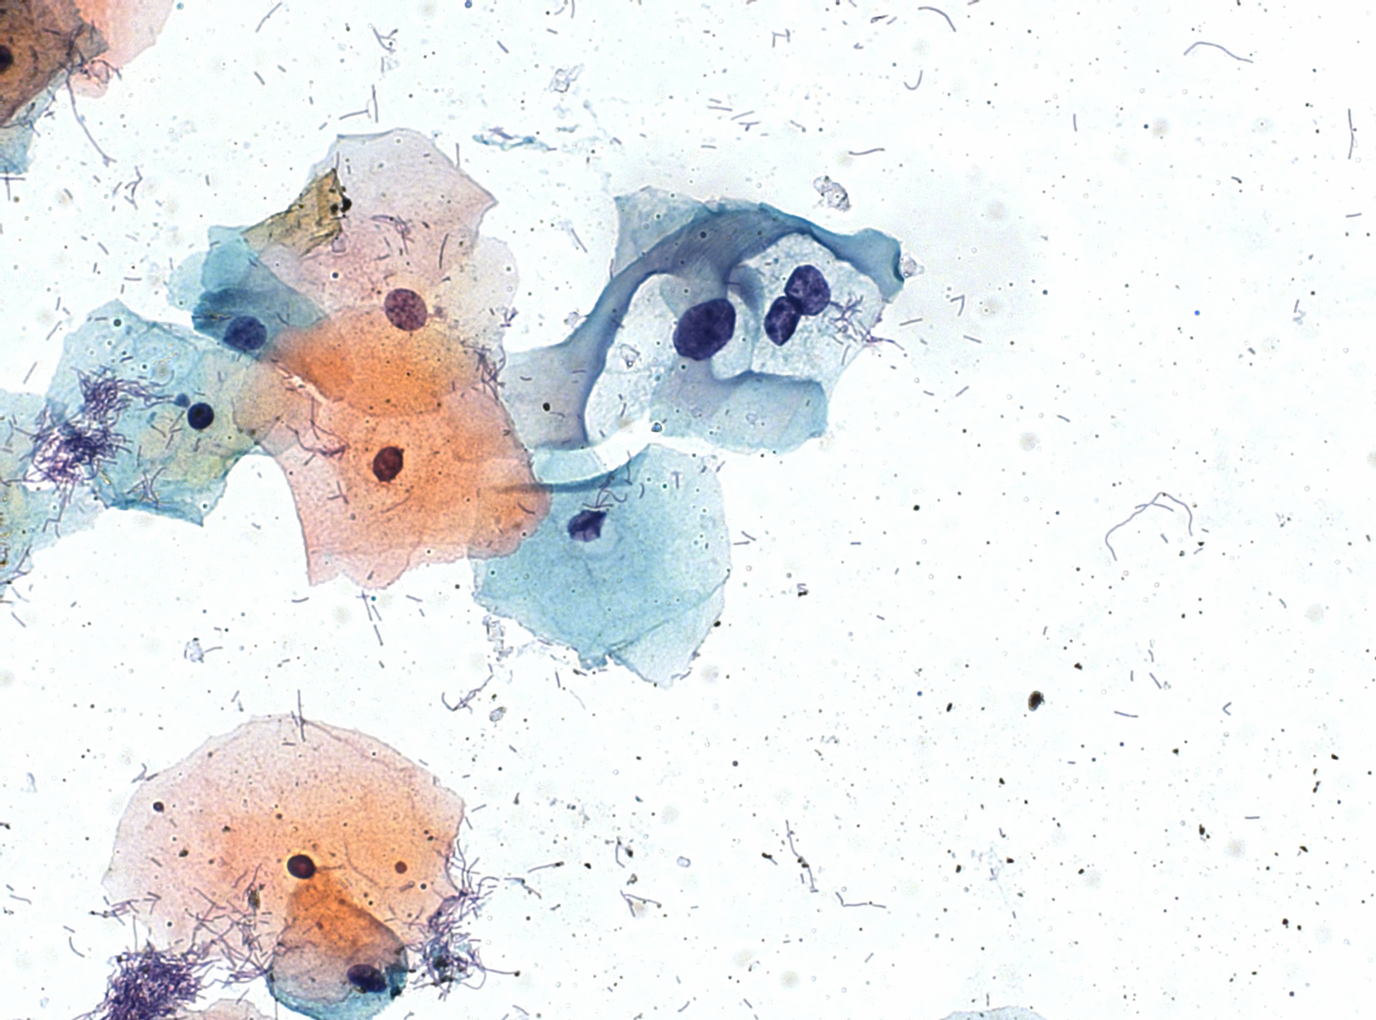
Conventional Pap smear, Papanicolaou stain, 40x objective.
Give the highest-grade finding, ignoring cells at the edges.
Low-grade (ASC-US or LSIL).
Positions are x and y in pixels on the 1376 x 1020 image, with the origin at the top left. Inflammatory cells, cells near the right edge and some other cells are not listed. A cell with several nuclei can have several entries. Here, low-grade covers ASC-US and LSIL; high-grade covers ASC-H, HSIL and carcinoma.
Low-grade (ASC-US or LSIL): x=811, y=287; x=783, y=315; x=704, y=328
Negative for intraepithelial lesion or malignancy (NILM): x=408, y=310; x=243, y=335; x=201, y=415; x=387, y=457; x=583, y=522; x=301, y=864; x=367, y=979
Listed nuclei by grade: 7 NILM and 3 low-grade.